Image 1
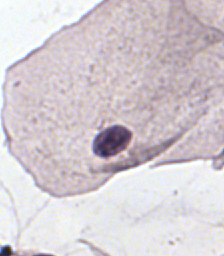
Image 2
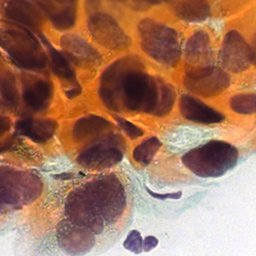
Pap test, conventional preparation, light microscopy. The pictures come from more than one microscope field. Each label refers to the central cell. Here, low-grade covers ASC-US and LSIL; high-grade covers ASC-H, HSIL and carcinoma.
Image 1: negative for intraepithelial lesion or malignancy (NILM)
Image 2: high-grade